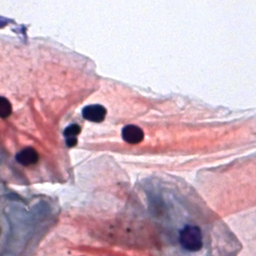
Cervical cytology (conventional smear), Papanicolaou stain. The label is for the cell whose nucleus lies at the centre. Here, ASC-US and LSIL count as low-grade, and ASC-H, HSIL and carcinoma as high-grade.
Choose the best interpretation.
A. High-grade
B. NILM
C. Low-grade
B. NILM